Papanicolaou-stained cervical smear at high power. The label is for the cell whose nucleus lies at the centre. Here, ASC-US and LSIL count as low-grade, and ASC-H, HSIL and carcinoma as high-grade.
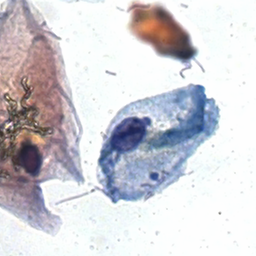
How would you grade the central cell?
Read as negative for intraepithelial lesion or malignancy (NILM).